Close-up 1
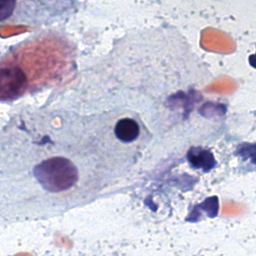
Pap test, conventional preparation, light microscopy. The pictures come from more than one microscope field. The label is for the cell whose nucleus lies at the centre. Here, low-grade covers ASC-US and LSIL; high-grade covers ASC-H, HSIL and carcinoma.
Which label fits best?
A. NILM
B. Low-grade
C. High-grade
A. NILM
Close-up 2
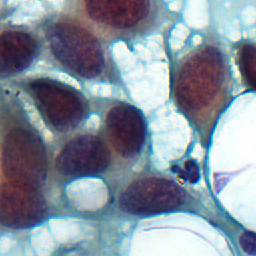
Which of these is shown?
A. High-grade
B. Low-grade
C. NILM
A. High-grade